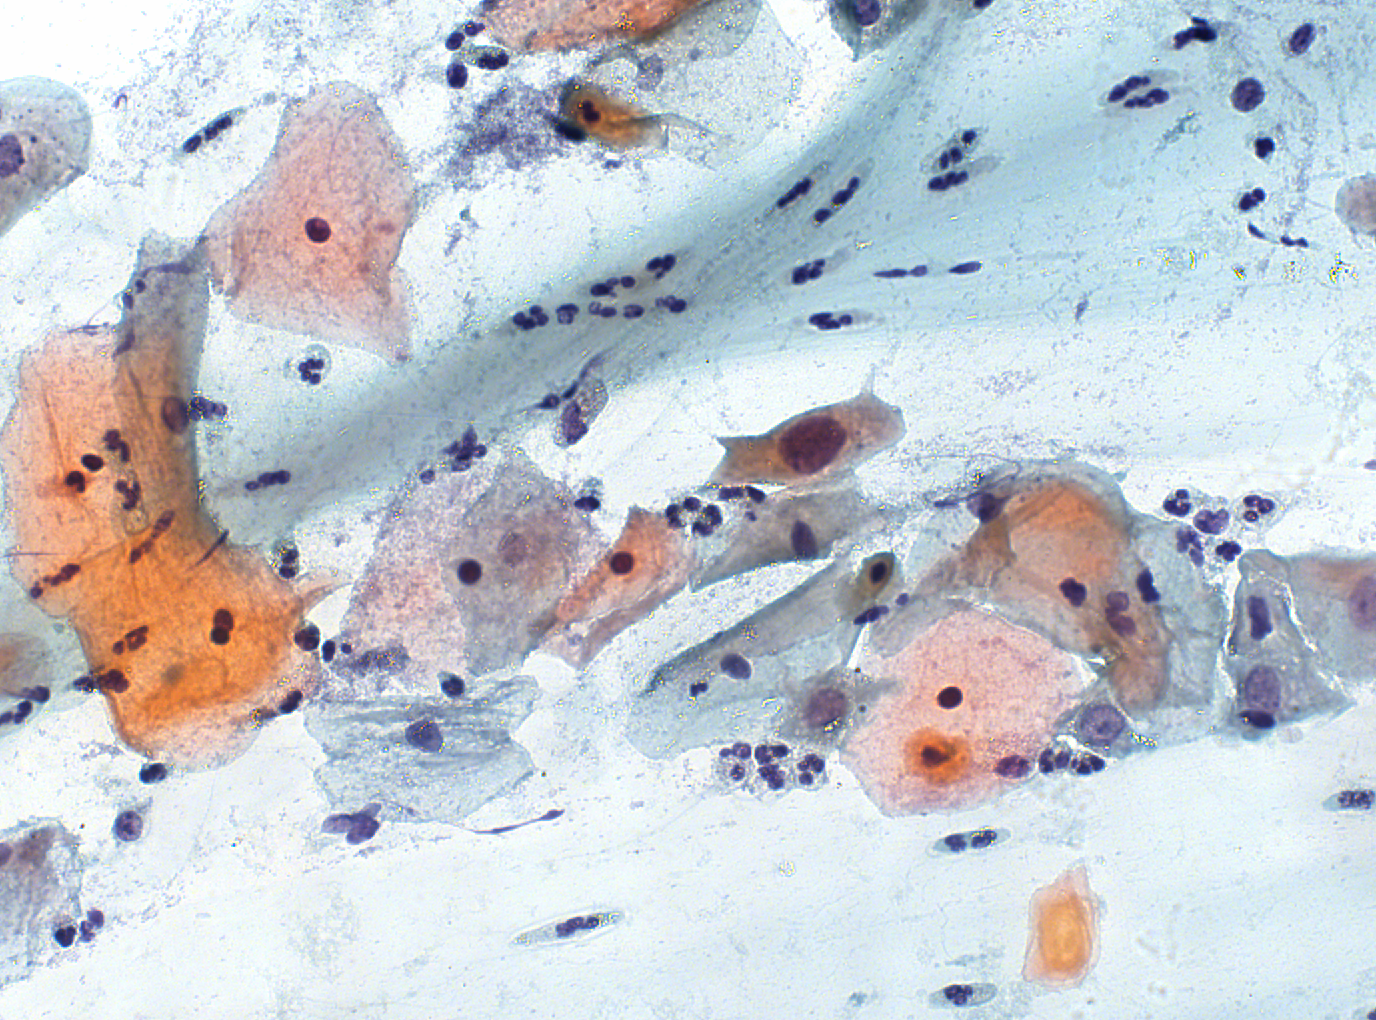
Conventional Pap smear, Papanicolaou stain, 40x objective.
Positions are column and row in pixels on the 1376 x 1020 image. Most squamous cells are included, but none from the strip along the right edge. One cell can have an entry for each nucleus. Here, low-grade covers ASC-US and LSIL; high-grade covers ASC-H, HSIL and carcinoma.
Low-grade (ASC-US or LSIL): column 809, row 441
Negative for intraepithelial lesion or malignancy (NILM): column 868, row 5; column 9, row 155; column 322, row 222; column 175, row 415; column 95, row 462; column 813, row 546; column 613, row 564; column 469, row 574; column 1087, row 590; column 234, row 610; column 732, row 674; column 1263, row 690; column 962, row 691; column 813, row 709; column 1100, row 724; column 429, row 727
Listed nuclei by grade: 16 NILM and 1 low-grade.
Most severe finding listed: low-grade (ASC-US or LSIL).